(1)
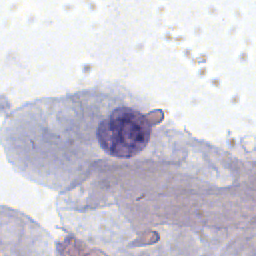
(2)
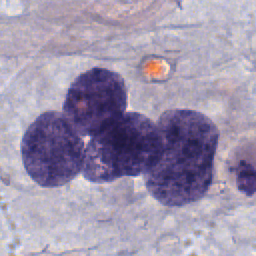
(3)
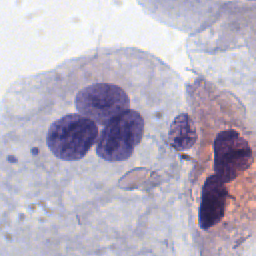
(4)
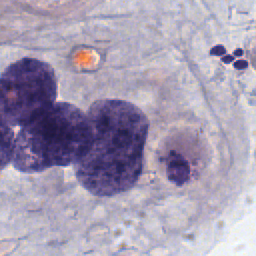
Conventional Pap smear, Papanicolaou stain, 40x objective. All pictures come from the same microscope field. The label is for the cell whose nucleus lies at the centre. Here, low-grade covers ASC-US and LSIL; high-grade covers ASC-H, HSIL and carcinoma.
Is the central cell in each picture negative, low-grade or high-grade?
Image 1: low-grade
Image 2: low-grade
Image 3: low-grade
Image 4: low-grade